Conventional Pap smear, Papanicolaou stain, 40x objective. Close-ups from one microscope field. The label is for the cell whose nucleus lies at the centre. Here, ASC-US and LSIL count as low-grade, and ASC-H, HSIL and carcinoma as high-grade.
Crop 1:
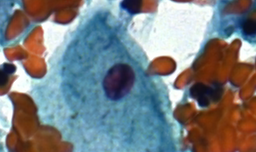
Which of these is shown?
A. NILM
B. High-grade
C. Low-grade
A. NILM
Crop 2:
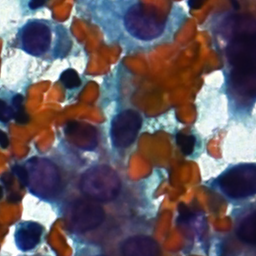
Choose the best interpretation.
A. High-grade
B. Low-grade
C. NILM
A. High-grade